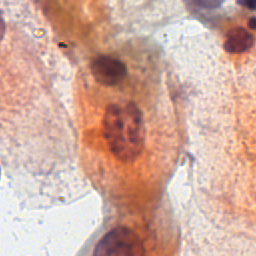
Conventional Pap smear, Papanicolaou stain, 40x objective.
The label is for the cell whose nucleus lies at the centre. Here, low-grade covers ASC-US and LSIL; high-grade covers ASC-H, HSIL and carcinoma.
{"grade": "low-grade"}